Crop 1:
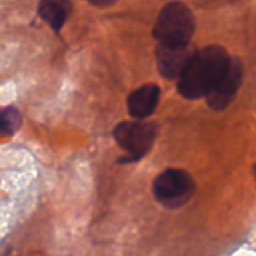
Papanicolaou-stained cervical smear at high power.
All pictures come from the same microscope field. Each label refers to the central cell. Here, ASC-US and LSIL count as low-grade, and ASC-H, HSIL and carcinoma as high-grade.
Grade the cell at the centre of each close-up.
Seen here: negative for intraepithelial lesion or malignancy (NILM).
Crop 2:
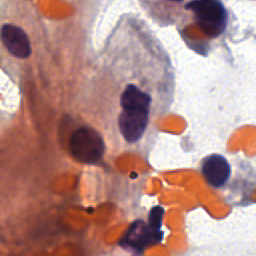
Classified as negative for intraepithelial lesion or malignancy (NILM).
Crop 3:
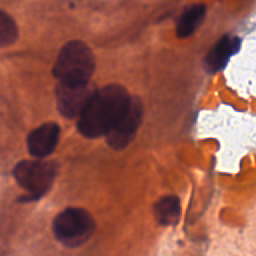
Low-grade range, ASC-US to LSIL.
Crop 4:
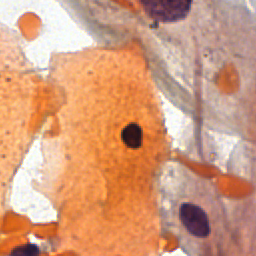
Interpretation: negative for intraepithelial lesion or malignancy (NILM).
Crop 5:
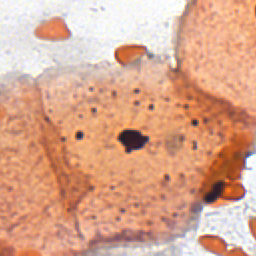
Read as negative for intraepithelial lesion or malignancy (NILM).